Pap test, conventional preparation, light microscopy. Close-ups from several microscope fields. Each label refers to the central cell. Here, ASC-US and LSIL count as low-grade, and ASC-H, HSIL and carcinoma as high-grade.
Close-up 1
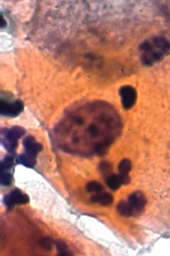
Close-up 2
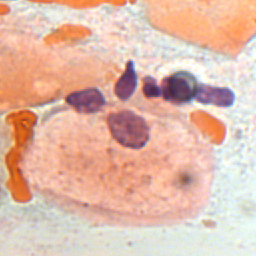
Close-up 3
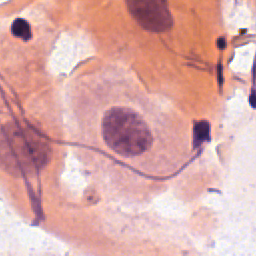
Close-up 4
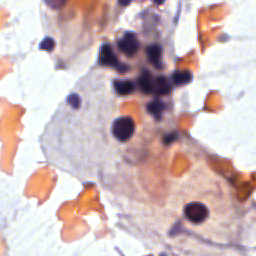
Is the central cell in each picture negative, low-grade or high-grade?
Close-up 1: low-grade
Close-up 2: negative for intraepithelial lesion or malignancy (NILM)
Close-up 3: low-grade
Close-up 4: negative for intraepithelial lesion or malignancy (NILM)